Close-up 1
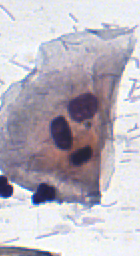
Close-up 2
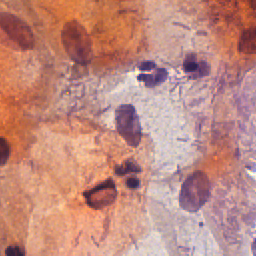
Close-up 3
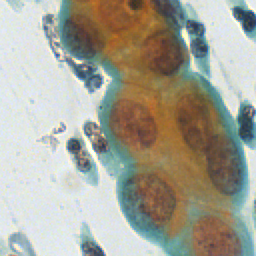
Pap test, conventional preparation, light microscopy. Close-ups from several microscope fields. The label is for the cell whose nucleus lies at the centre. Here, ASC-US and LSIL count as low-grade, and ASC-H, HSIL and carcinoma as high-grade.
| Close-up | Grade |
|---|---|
| 1 | negative (NILM) |
| 2 | negative (NILM) |
| 3 | high-grade (ASC-H or worse) |